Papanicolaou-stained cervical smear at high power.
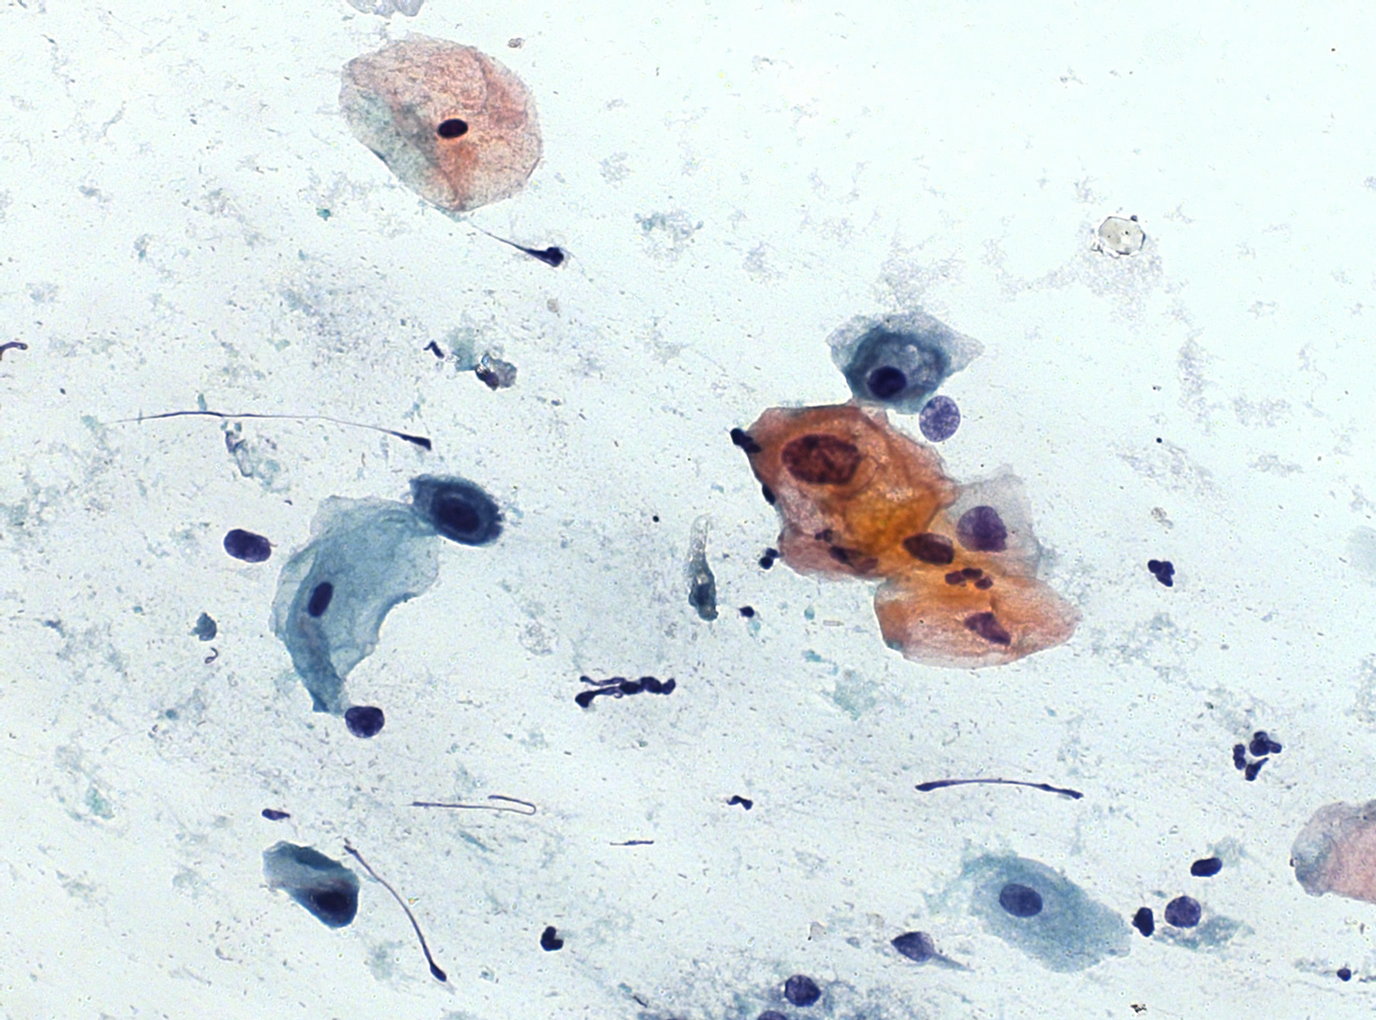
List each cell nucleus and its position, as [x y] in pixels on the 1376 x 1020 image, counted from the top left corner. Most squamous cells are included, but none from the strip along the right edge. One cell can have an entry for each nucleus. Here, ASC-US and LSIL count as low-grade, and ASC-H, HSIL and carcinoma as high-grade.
1. NILM: [458 124]
2. Low-grade: [880 383]
3. Low-grade: [819 459]
4. Low-grade: [458 514]
5. Low-grade: [985 528]
6. Low-grade: [927 555]
7. Low-grade: [853 560]
8. NILM: [319 600]
9. Low-grade: [992 629]
10. NILM: [330 894]
11. NILM: [1022 899]
Listed nuclei by grade: 7 low-grade and 4 NILM.
Highest grade among these cells: atypical or low-grade squamous change (ASC-US or LSIL).